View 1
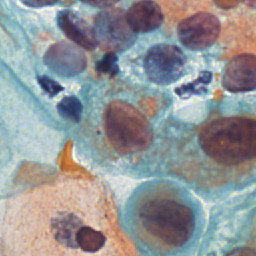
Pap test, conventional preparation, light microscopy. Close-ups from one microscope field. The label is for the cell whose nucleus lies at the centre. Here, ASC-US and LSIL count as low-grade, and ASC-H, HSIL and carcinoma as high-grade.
High-grade squamous abnormality (ASC-H, HSIL or carcinoma).
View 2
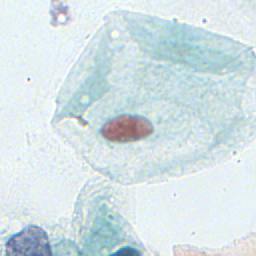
Interpretation: NILM.
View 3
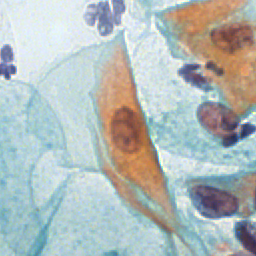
NILM.